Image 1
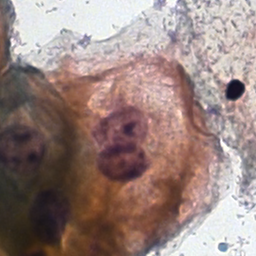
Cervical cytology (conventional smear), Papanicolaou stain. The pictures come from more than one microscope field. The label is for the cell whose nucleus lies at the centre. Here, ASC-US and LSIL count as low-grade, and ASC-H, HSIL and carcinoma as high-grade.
Low-grade.
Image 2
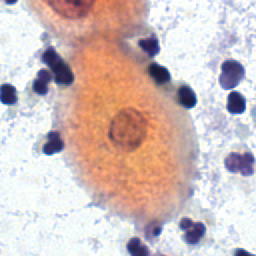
Seen here: low-grade.
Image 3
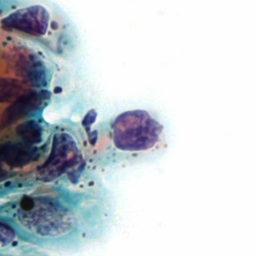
Classified as high-grade (ASC-H or worse).
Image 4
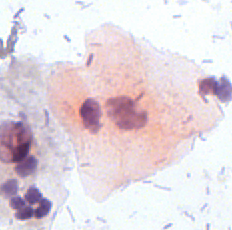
Negative for intraepithelial lesion or malignancy (NILM).
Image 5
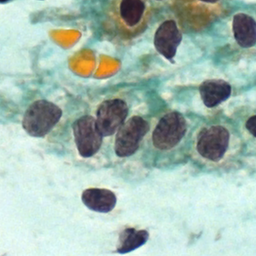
Interpretation: negative for intraepithelial lesion or malignancy (NILM).
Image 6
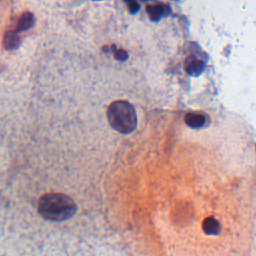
Classified as negative for intraepithelial lesion or malignancy (NILM).
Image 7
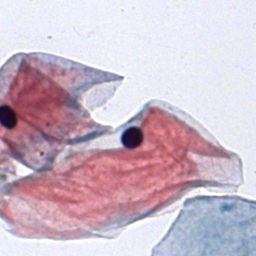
Seen here: negative for intraepithelial lesion or malignancy (NILM).
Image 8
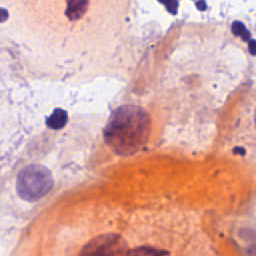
Classified as low-grade.